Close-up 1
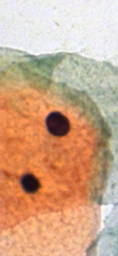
Cervical cytology (conventional smear), Papanicolaou stain.
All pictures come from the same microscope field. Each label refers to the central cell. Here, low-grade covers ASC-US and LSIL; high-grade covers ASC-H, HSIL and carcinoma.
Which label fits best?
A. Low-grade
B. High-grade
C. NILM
C. NILM
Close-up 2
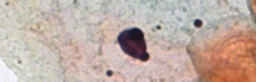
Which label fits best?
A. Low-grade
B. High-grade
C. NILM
C. NILM
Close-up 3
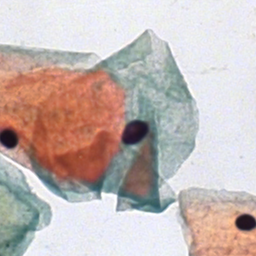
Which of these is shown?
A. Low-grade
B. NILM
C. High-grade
B. NILM